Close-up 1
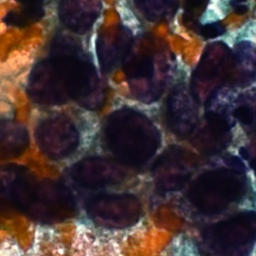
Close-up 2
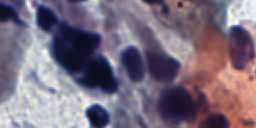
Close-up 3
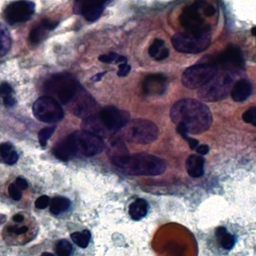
Pap test, conventional preparation, light microscopy.
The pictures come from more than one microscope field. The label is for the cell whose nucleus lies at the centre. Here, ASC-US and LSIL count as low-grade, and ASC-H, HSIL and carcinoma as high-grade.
Close-up 1: high-grade (ASC-H or worse)
Close-up 2: negative (NILM)
Close-up 3: high-grade (ASC-H or worse)